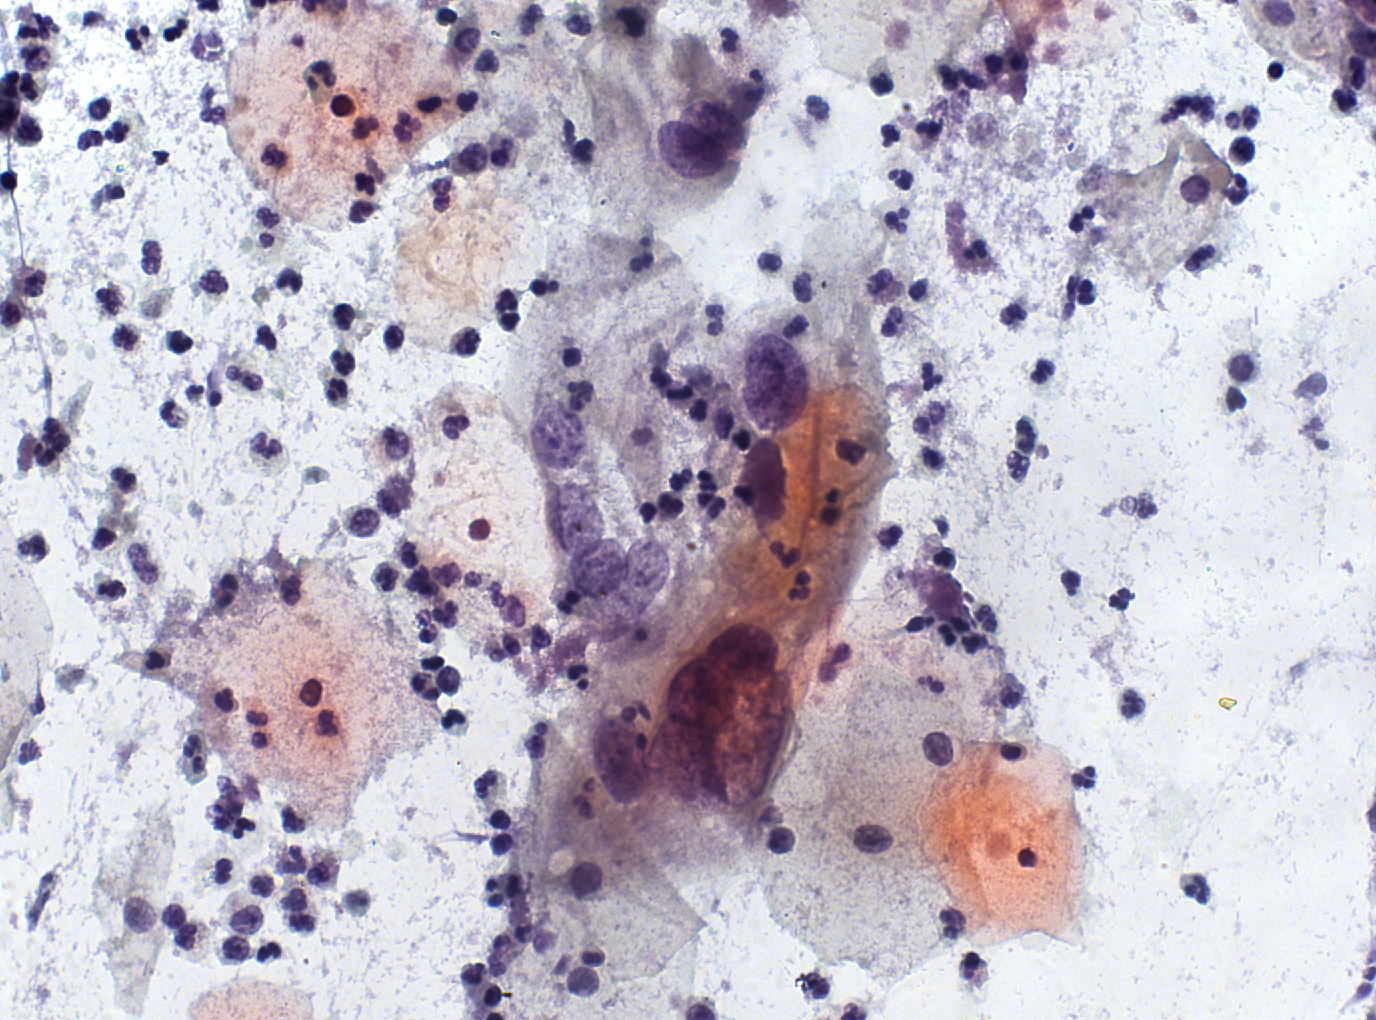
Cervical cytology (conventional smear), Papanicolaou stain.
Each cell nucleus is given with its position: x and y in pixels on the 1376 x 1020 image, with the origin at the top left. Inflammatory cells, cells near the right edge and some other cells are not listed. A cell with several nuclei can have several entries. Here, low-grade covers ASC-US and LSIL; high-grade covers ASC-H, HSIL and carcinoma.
- x=343, y=98: NILM
- x=719, y=124: low-grade
- x=692, y=154: low-grade
- x=1193, y=187: NILM
- x=573, y=360: NILM
- x=780, y=378: low-grade
- x=564, y=434: low-grade
- x=858, y=458: NILM
- x=582, y=521: low-grade
- x=479, y=531: NILM
- x=598, y=565: low-grade
- x=655, y=569: low-grade
- x=748, y=647: low-grade
- x=713, y=695: low-grade
- x=312, y=699: NILM
- x=755, y=743: low-grade
- x=683, y=750: low-grade
- x=944, y=760: NILM
- x=615, y=766: low-grade
- x=870, y=840: NILM
- x=1028, y=858: NILM
- x=599, y=885: NILM
- x=148, y=915: NILM
- x=589, y=984: NILM
Listed nuclei by grade: 12 NILM and 12 low-grade.
Highest grade among these cells: atypical or low-grade squamous change (ASC-US or LSIL).